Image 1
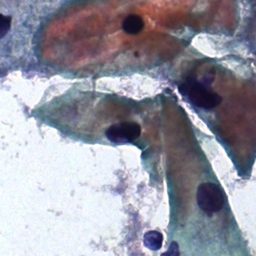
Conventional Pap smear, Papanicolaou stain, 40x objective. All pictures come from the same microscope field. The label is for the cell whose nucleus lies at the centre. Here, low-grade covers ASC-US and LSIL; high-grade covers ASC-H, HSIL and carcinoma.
Read as negative for intraepithelial lesion or malignancy (NILM).
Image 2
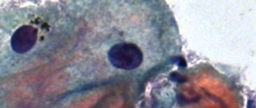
Classified as negative for intraepithelial lesion or malignancy (NILM).
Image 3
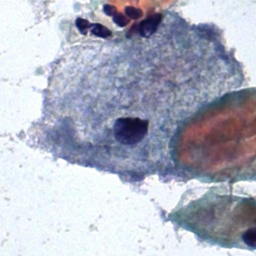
Interpretation: negative for intraepithelial lesion or malignancy (NILM).